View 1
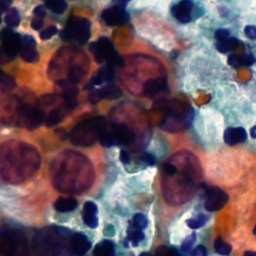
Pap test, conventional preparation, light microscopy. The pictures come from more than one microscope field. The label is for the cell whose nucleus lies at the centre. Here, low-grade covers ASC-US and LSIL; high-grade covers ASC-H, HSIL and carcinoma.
{"grade": "high-grade"}
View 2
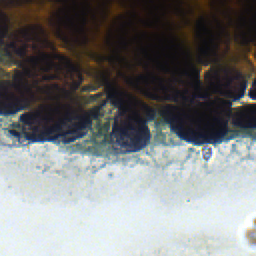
{"grade": "high-grade"}
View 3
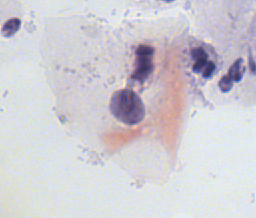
{"grade": "NILM"}